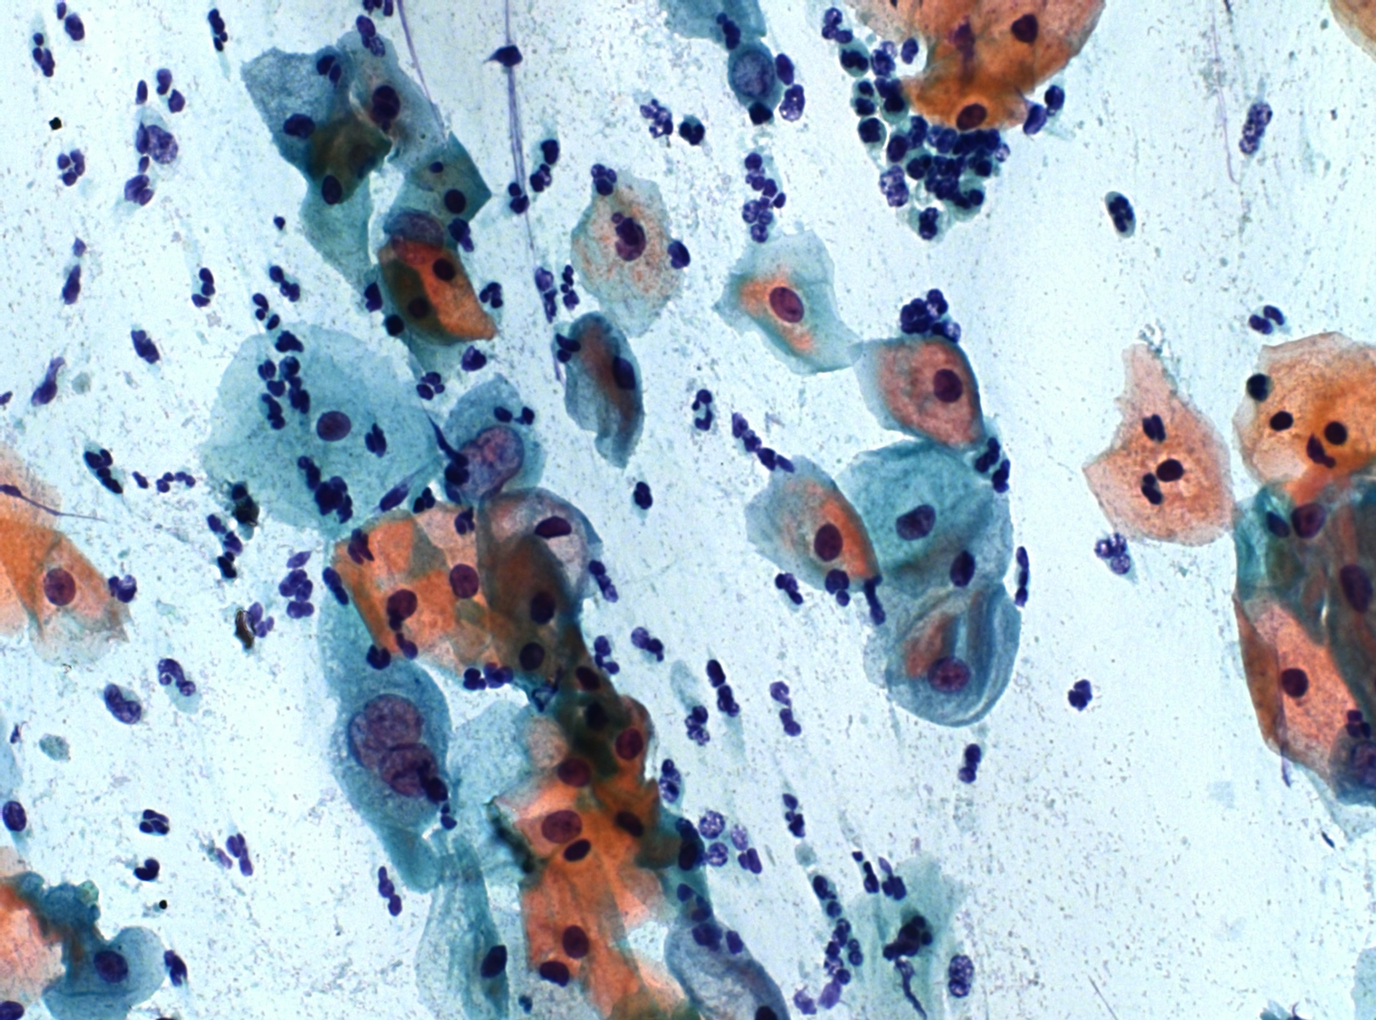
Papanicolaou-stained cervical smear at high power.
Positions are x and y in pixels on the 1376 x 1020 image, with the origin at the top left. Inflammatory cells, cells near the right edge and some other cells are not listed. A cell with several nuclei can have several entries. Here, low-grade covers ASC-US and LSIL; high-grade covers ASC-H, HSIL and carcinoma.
Low-grade range, ASC-US to LSIL: x=417, y=236; x=505, y=447; x=476, y=468; x=396, y=716; x=364, y=743; x=410, y=764; x=413, y=780
Negative (NILM): x=1026, y=29; x=748, y=75; x=387, y=99; x=968, y=116; x=300, y=130; x=338, y=192; x=456, y=196; x=631, y=247; x=446, y=271; x=787, y=308; x=622, y=378; x=947, y=390; x=334, y=421; x=1170, y=470; x=552, y=522; x=918, y=523; x=827, y=539; x=962, y=565; x=466, y=578; x=63, y=590; x=403, y=603; x=539, y=609; x=538, y=655; x=590, y=675; x=955, y=678; x=591, y=706; x=623, y=743; x=571, y=767; x=560, y=821; x=631, y=822; x=576, y=850; x=684, y=859; x=909, y=939; x=578, y=942; x=496, y=958; x=112, y=964; x=555, y=968
Highest grade among these cells: atypical or low-grade squamous change (ASC-US or LSIL).